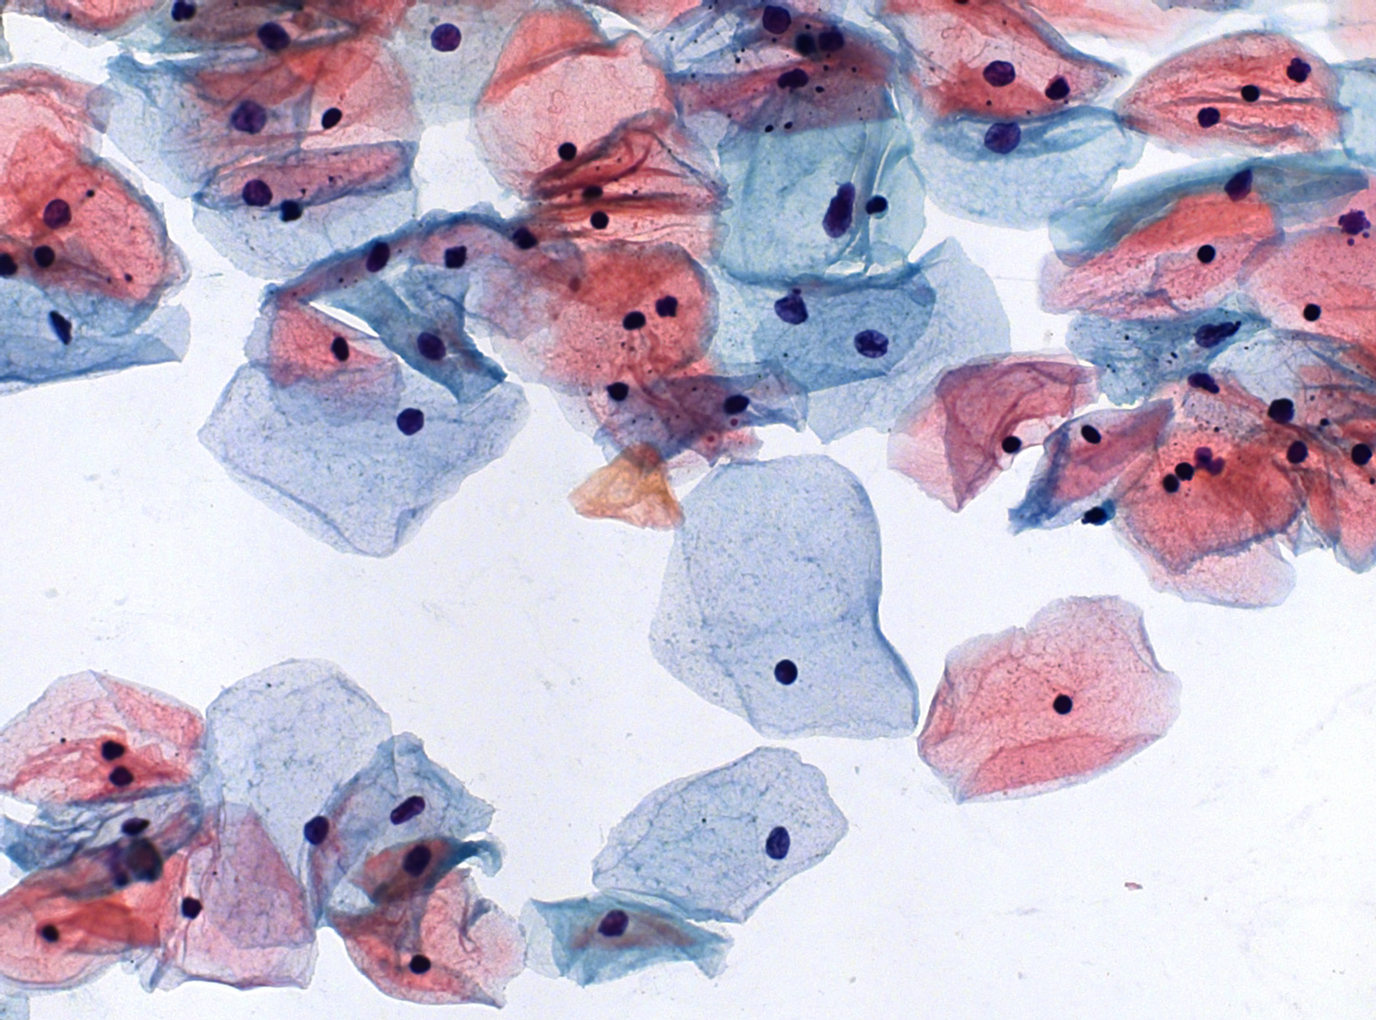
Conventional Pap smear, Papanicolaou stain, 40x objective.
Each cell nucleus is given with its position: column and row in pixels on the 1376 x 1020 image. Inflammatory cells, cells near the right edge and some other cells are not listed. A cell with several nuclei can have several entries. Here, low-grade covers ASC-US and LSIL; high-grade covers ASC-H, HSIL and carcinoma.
Negative (NILM): column 775, row 18; column 447, row 35; column 278, row 36; column 834, row 40; column 999, row 72; column 1060, row 84; column 1252, row 91; column 250, row 116; column 336, row 118; column 1001, row 136; column 570, row 152; column 1242, row 184; column 595, row 190; column 261, row 195; column 846, row 197; column 60, row 211; column 840, row 221; column 602, row 223; column 526, row 237; column 1205, row 253; column 458, row 254; column 44, row 255; column 379, row 259; column 793, row 305; column 667, row 306; column 632, row 322; column 63, row 323; column 1211, row 332; column 874, row 342; column 433, row 346; column 342, row 350; column 621, row 392; column 737, row 401; column 412, row 422; column 1093, row 433; column 1012, row 442; column 1184, row 471; column 785, row 669; column 1063, row 701; column 121, row 773; column 407, row 807; column 133, row 821; column 322, row 829; column 781, row 840; column 419, row 860; column 193, row 905; column 613, row 923; column 52, row 932; column 423, row 962
Most severe finding listed: negative for intraepithelial lesion or malignancy (NILM).